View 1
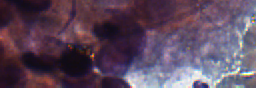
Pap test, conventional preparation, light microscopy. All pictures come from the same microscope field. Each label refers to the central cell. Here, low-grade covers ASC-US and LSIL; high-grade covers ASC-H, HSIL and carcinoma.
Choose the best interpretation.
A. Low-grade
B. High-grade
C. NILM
C. NILM
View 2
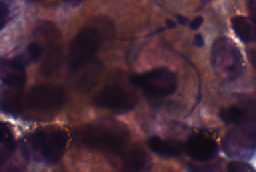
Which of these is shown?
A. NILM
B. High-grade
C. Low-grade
A. NILM
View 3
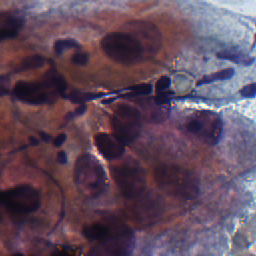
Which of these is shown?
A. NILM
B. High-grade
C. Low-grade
A. NILM